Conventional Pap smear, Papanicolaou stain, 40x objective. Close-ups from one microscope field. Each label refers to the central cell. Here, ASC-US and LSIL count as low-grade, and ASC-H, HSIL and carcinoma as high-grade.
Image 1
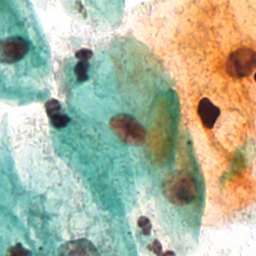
Grade: NILM
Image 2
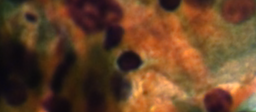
Grade: NILM
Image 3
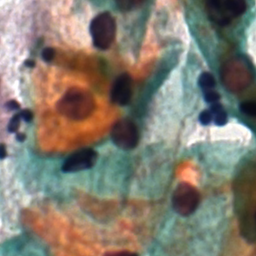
Grade: NILM
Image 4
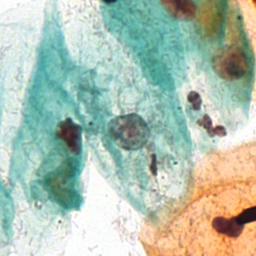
Grade: NILM